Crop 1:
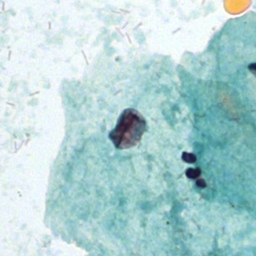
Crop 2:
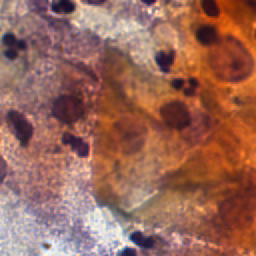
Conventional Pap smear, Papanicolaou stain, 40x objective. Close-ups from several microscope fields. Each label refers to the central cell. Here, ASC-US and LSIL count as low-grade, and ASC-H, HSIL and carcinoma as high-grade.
{"crop_1": "NILM", "crop_2": "NILM"}